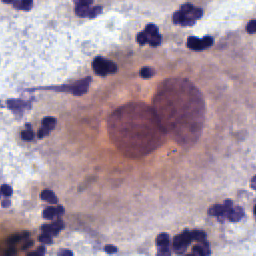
Conventional Pap smear, Papanicolaou stain, 40x objective.
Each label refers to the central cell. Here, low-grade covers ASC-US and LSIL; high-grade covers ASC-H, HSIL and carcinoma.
Interpretation: low-grade range, ASC-US to LSIL.